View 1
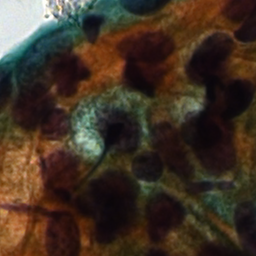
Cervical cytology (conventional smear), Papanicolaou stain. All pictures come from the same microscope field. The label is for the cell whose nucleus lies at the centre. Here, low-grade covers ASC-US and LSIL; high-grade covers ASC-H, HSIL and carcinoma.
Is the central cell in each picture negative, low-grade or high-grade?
High-grade (ASC-H or worse).
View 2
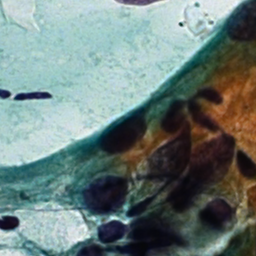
Seen here: high-grade (ASC-H or worse).
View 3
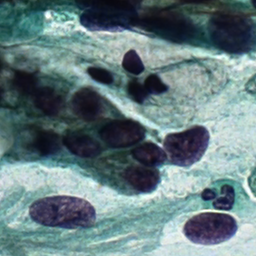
Interpretation: high-grade (ASC-H or worse).
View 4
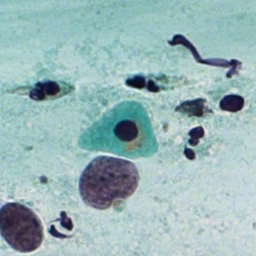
Negative for intraepithelial lesion or malignancy (NILM).
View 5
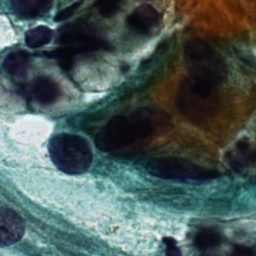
High-grade (ASC-H or worse).
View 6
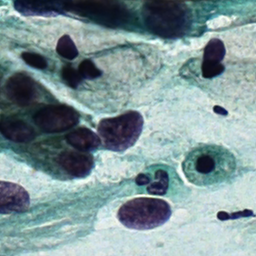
Classified as high-grade (ASC-H or worse).
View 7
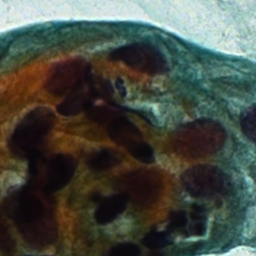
High-grade (ASC-H or worse).
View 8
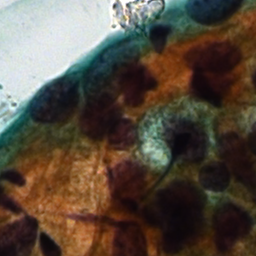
Seen here: high-grade (ASC-H or worse).